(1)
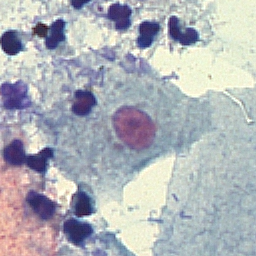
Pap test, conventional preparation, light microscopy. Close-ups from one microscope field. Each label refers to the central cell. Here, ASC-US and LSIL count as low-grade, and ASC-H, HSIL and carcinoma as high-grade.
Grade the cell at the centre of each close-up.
Seen here: NILM.
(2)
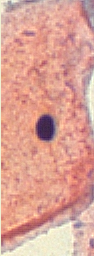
Classified as NILM.
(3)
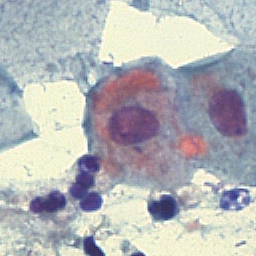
NILM.
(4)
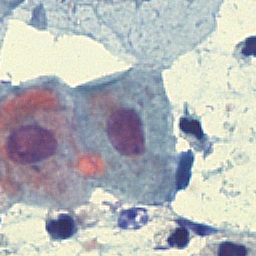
Read as NILM.
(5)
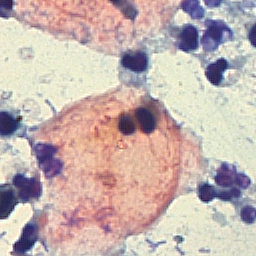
Seen here: NILM.
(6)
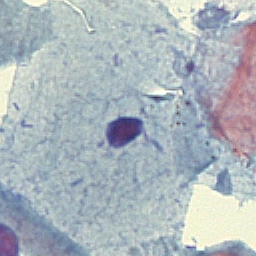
Classified as NILM.